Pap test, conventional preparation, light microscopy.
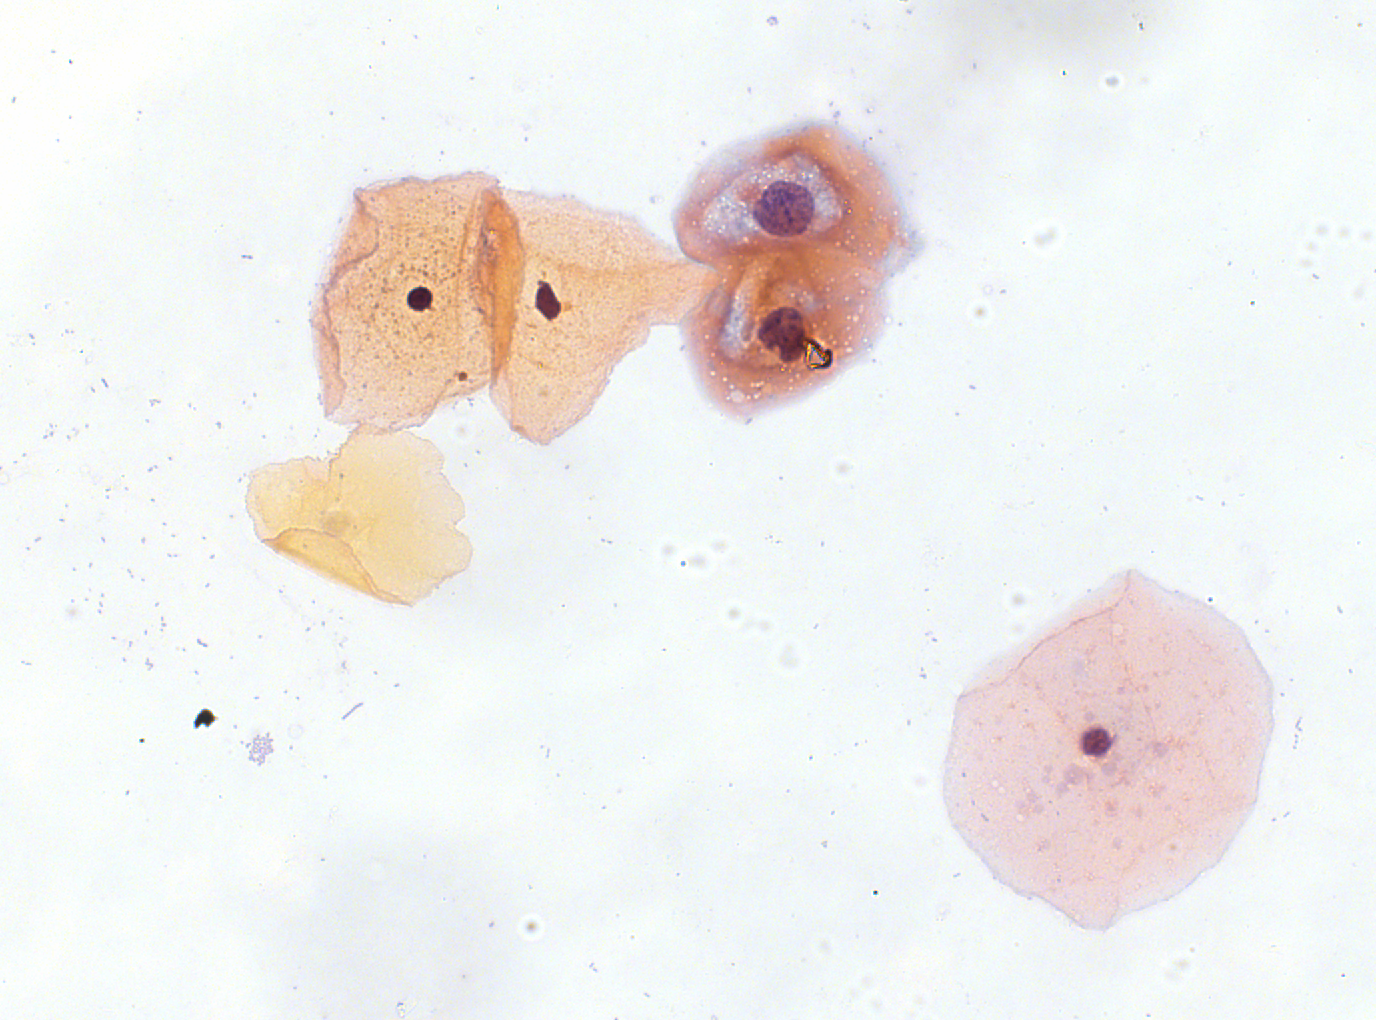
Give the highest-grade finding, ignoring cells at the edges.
Atypical or low-grade squamous change (ASC-US or LSIL).
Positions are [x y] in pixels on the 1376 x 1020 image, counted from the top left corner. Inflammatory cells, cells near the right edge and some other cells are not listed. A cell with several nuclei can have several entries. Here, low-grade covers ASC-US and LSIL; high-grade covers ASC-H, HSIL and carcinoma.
Low-grade at [782 210]
NILM at [420 291]
NILM at [552 301]
Low-grade at [782 328]
NILM at [1100 737]